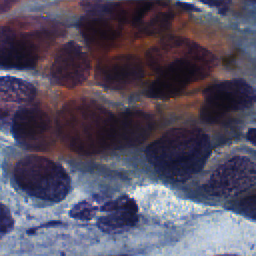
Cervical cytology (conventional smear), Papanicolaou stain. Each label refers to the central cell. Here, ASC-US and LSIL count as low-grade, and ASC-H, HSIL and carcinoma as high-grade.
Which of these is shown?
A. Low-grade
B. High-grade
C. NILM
B. High-grade